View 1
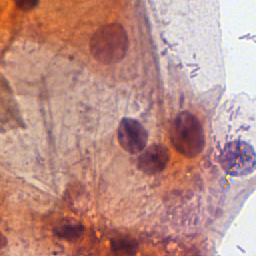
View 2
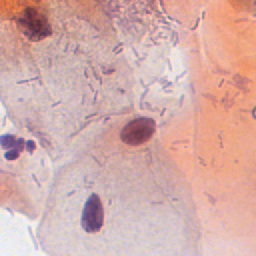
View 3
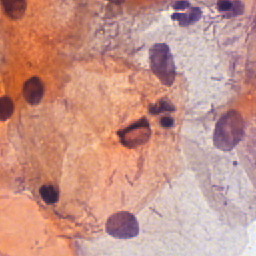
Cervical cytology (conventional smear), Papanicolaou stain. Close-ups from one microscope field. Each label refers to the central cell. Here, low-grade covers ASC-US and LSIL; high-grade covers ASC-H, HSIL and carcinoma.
View 1: negative for intraepithelial lesion or malignancy (NILM)
View 2: negative for intraepithelial lesion or malignancy (NILM)
View 3: negative for intraepithelial lesion or malignancy (NILM)